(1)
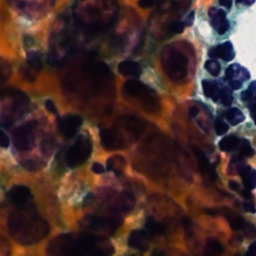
Conventional Pap smear, Papanicolaou stain, 40x objective.
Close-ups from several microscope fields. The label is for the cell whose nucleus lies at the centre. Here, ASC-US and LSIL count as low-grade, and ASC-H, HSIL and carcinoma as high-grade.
Interpretation: high-grade squamous abnormality (ASC-H, HSIL or carcinoma).
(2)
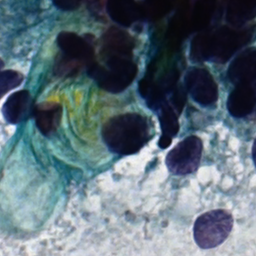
Classified as high-grade squamous abnormality (ASC-H, HSIL or carcinoma).